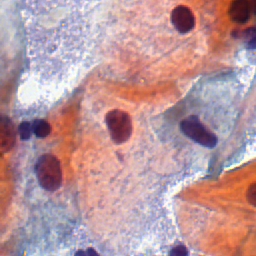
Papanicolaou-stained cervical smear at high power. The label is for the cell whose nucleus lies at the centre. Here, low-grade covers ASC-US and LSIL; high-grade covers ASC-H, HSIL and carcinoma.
Grade: negative for intraepithelial lesion or malignancy (NILM)